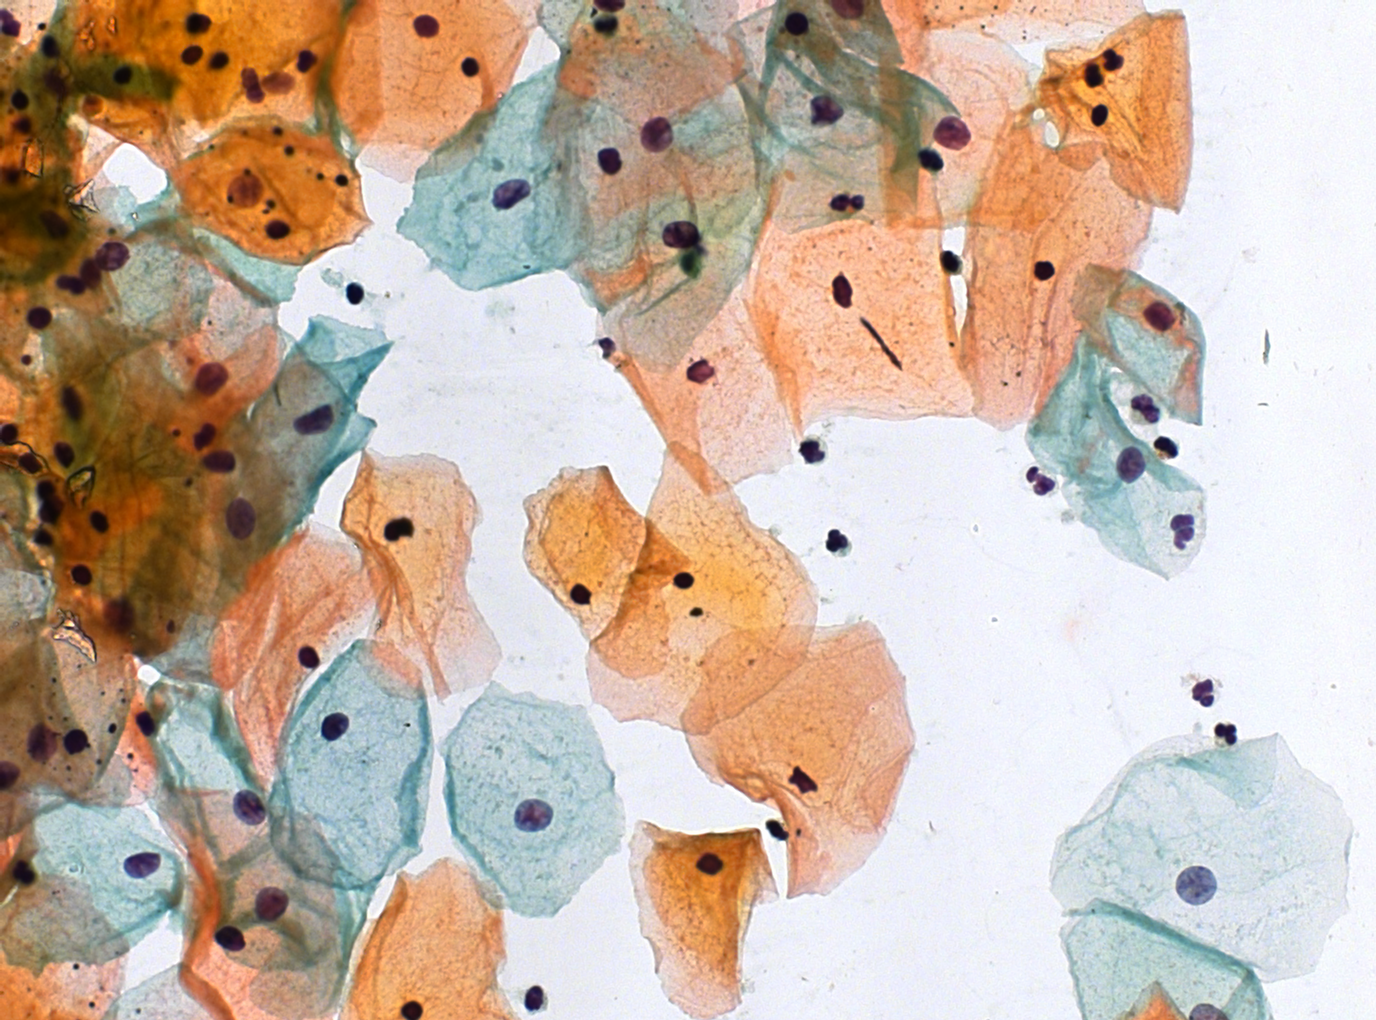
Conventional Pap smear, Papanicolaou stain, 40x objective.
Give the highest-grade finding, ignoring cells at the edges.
Negative (NILM).
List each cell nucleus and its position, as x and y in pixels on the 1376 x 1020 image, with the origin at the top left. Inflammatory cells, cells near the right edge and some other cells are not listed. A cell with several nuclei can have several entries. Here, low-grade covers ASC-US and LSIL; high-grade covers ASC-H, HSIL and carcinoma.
NILM at x=427, y=19
NILM at x=192, y=58
NILM at x=123, y=67
NILM at x=470, y=69
NILM at x=279, y=84
NILM at x=14, y=98
NILM at x=835, y=110
NILM at x=1097, y=114
NILM at x=959, y=128
NILM at x=668, y=139
NILM at x=605, y=157
NILM at x=509, y=184
NILM at x=244, y=190
NILM at x=284, y=222
NILM at x=683, y=238
NILM at x=114, y=258
NILM at x=1045, y=273
NILM at x=93, y=279
NILM at x=842, y=289
NILM at x=40, y=311
NILM at x=1160, y=313
NILM at x=690, y=372
NILM at x=213, y=379
NILM at x=325, y=416
NILM at x=225, y=457
NILM at x=1137, y=463
NILM at x=92, y=509
NILM at x=247, y=515
NILM at x=398, y=534
NILM at x=675, y=575
NILM at x=89, y=580
NILM at x=584, y=586
NILM at x=310, y=651
NILM at x=333, y=730
NILM at x=79, y=732
NILM at x=803, y=775
NILM at x=533, y=809
NILM at x=245, y=810
NILM at x=710, y=860
NILM at x=150, y=864
NILM at x=1193, y=882
NILM at x=262, y=906
NILM at x=232, y=935
NILM at x=410, y=1005
NILM at x=1214, y=1017
Listed nuclei by grade: 45 NILM.